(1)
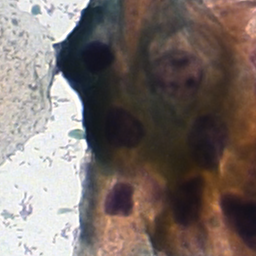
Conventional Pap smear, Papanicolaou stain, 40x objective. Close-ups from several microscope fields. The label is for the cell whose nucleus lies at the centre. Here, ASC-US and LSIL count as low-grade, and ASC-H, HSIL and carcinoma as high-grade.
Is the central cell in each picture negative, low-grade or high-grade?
Interpretation: low-grade.
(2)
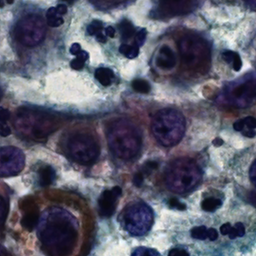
Interpretation: high-grade range, ASC-H to squamous cell carcinoma.
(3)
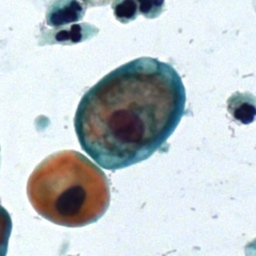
Negative (NILM).